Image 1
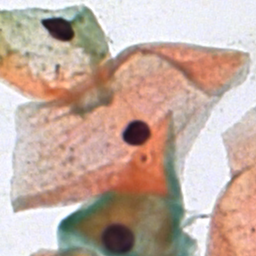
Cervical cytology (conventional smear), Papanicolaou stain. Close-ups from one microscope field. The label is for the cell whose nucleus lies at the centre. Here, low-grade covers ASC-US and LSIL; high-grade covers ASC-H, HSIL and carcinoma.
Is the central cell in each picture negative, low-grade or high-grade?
Classified as negative for intraepithelial lesion or malignancy (NILM).
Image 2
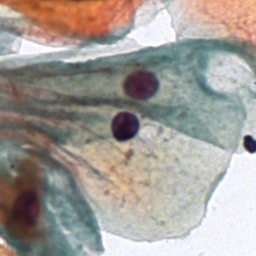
Negative for intraepithelial lesion or malignancy (NILM).
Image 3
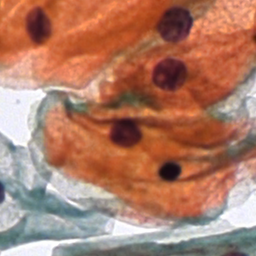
Read as negative for intraepithelial lesion or malignancy (NILM).
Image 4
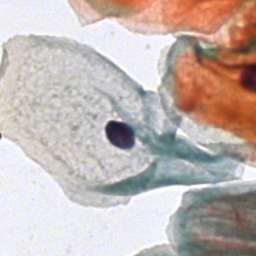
Negative for intraepithelial lesion or malignancy (NILM).
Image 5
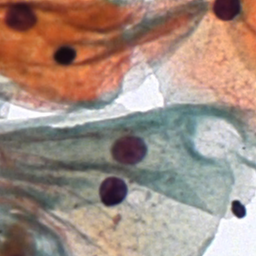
Interpretation: negative for intraepithelial lesion or malignancy (NILM).
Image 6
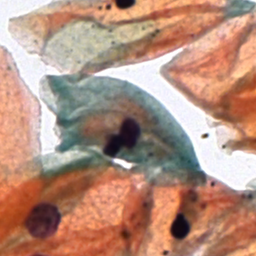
Negative for intraepithelial lesion or malignancy (NILM).